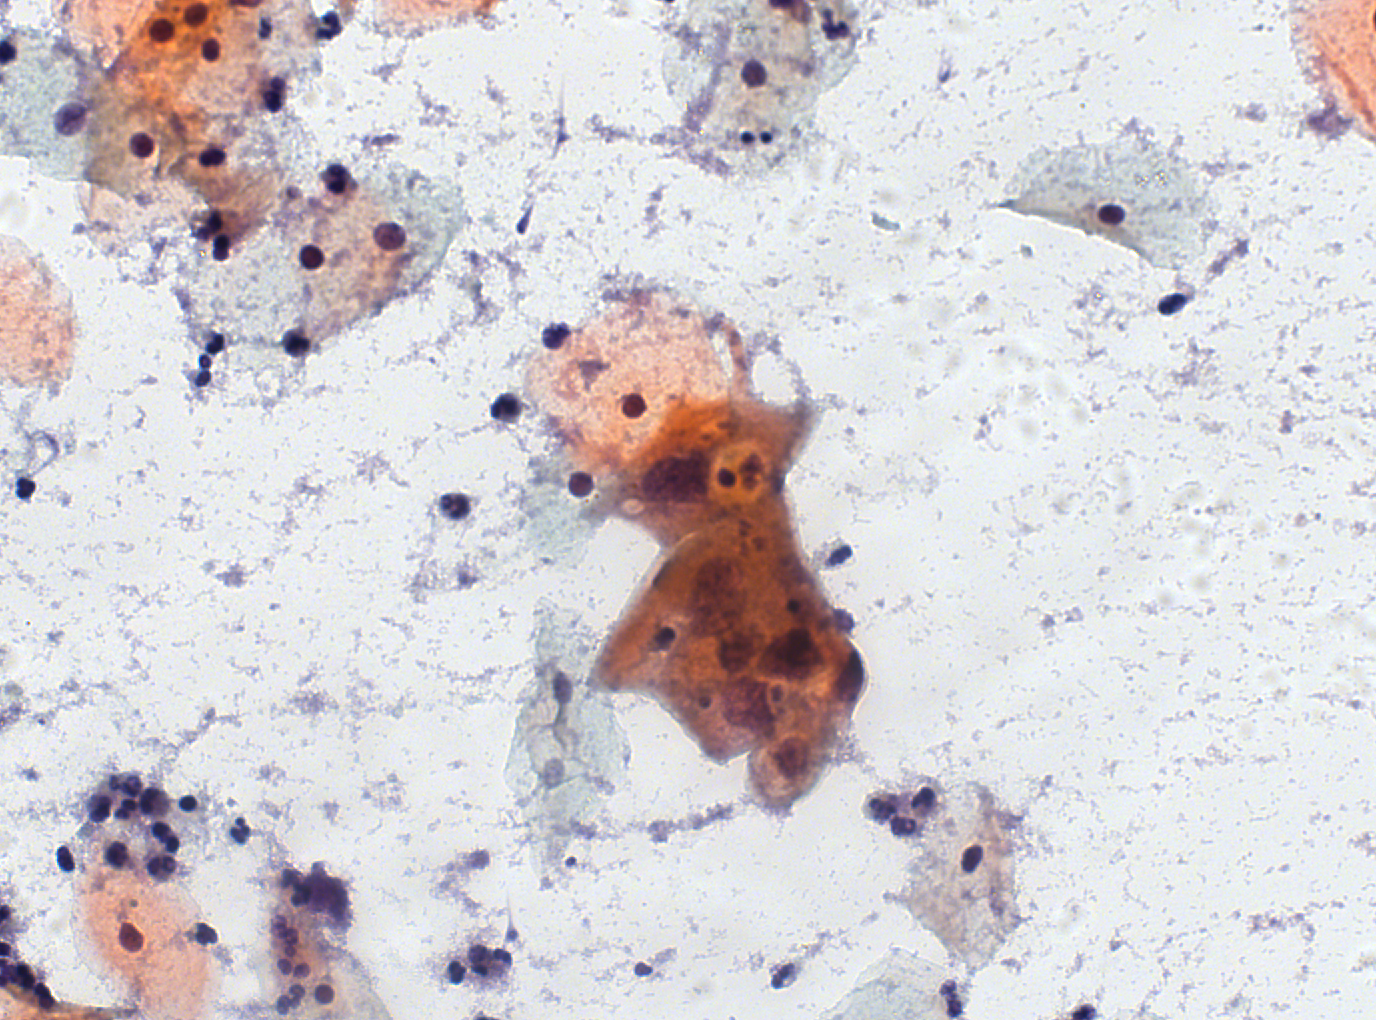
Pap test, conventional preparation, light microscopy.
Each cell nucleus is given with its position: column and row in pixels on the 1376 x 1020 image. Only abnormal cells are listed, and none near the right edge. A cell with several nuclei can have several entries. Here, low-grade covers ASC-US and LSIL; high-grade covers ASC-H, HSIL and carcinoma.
Low-grade (ASC-US or LSIL): column 673, row 479; column 715, row 576; column 718, row 605; column 735, row 648; column 790, row 659; column 748, row 701
Most severe finding listed: atypical or low-grade squamous change (ASC-US or LSIL).